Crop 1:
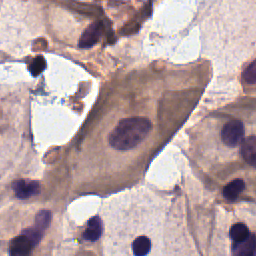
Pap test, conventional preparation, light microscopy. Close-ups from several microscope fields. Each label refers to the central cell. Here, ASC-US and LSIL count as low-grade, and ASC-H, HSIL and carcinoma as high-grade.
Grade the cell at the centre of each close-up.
Classified as NILM.
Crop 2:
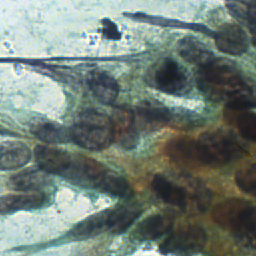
Read as high-grade range, ASC-H to squamous cell carcinoma.
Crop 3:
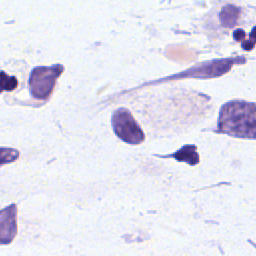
Seen here: NILM.
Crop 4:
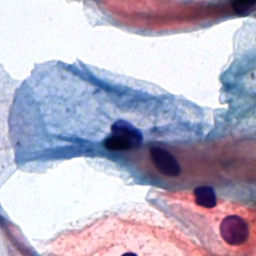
Interpretation: NILM.